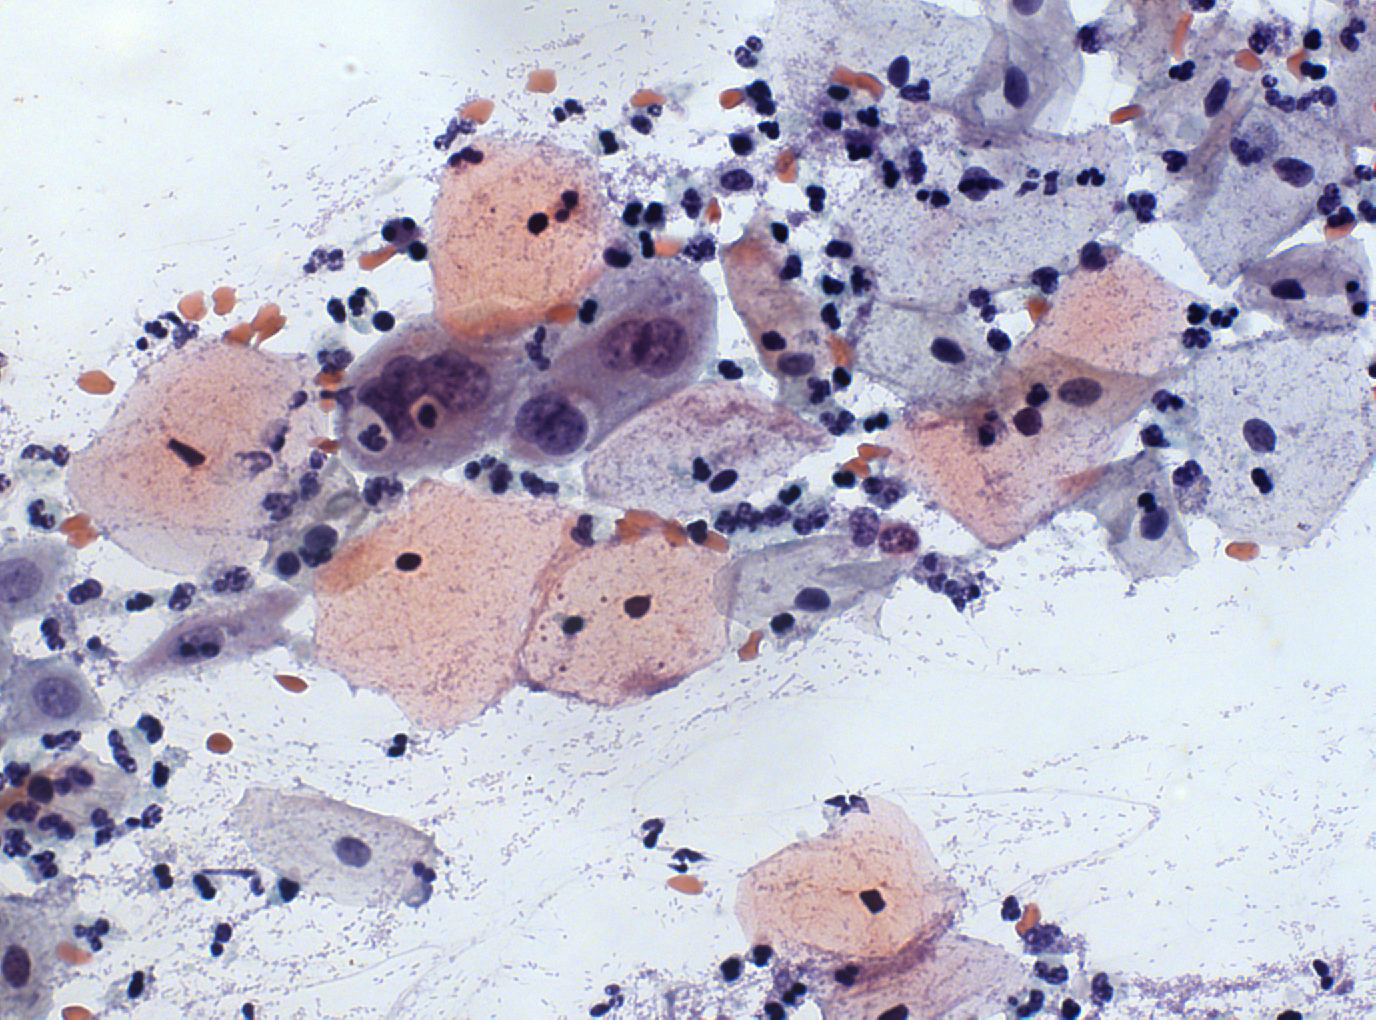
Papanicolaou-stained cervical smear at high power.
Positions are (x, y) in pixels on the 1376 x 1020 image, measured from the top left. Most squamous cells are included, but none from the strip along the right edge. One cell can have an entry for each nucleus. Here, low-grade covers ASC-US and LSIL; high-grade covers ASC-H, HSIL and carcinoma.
Atypical or low-grade squamous change (ASC-US or LSIL): (635, 335); (659, 344); (442, 360); (455, 379); (400, 381); (390, 406); (533, 414); (570, 429)
NILM: (899, 67); (1023, 82); (1223, 102); (978, 185); (538, 223); (943, 349); (785, 352); (1084, 389); (1039, 414); (1268, 436); (185, 443); (717, 478); (867, 515); (1157, 524); (314, 529); (905, 537); (415, 560); (17, 581); (809, 590); (640, 605); (199, 641); (59, 686); (47, 784); (354, 842); (873, 900); (22, 966); (896, 1013)
Listed nuclei by grade: 27 NILM and 8 low-grade.
Most severe finding listed: low-grade (ASC-US or LSIL).